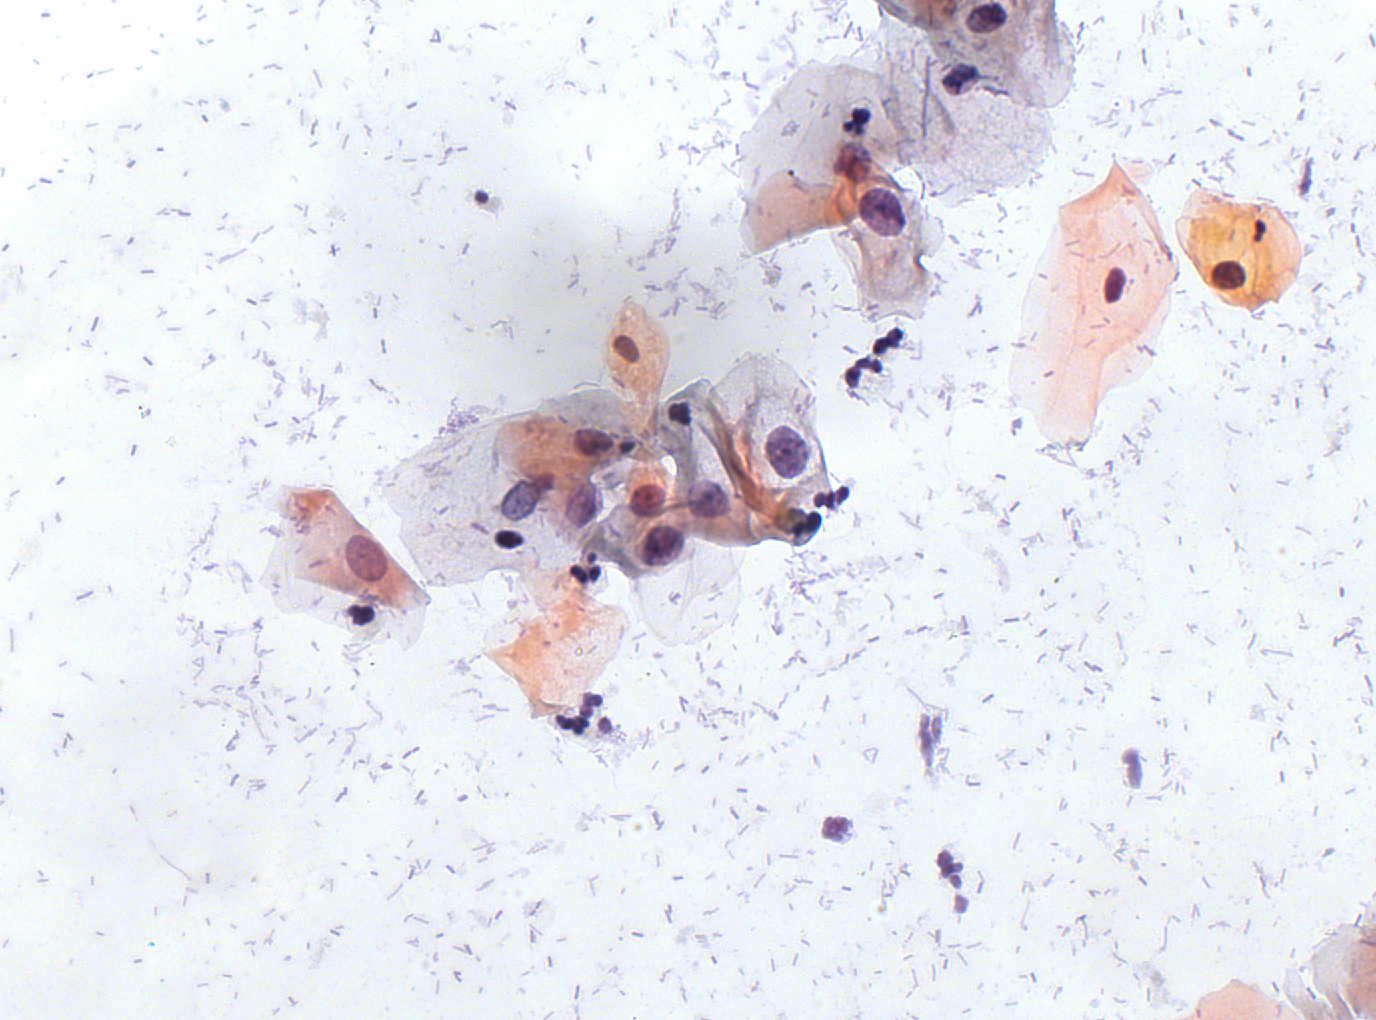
Papanicolaou-stained cervical smear at high power.
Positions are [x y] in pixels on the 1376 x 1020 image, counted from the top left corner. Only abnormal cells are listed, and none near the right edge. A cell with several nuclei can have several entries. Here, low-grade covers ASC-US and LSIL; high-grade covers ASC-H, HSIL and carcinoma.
1. Low-grade: [887 212]
2. Low-grade: [593 436]
3. Low-grade: [784 456]
4. Low-grade: [520 496]
5. Low-grade: [712 496]
6. Low-grade: [643 498]
7. Low-grade: [585 507]
8. Low-grade: [669 543]
9. Low-grade: [368 555]
Highest grade among these cells: atypical or low-grade squamous change (ASC-US or LSIL).